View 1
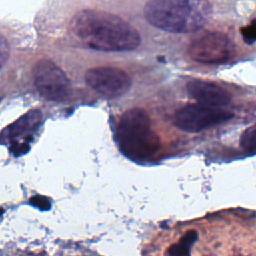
Conventional Pap smear, Papanicolaou stain, 40x objective.
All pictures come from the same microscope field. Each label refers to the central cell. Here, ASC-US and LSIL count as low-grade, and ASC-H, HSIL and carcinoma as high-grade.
Seen here: high-grade range, ASC-H to squamous cell carcinoma.
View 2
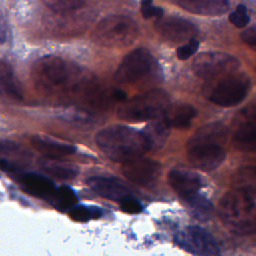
Read as high-grade range, ASC-H to squamous cell carcinoma.
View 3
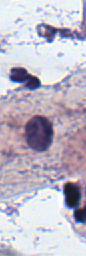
Classified as negative for intraepithelial lesion or malignancy (NILM).
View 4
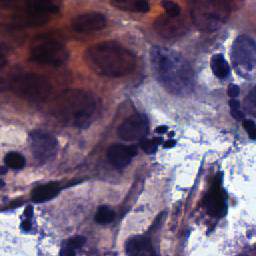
Classified as high-grade range, ASC-H to squamous cell carcinoma.
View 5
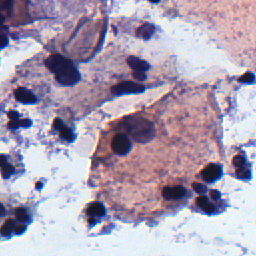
Read as negative for intraepithelial lesion or malignancy (NILM).